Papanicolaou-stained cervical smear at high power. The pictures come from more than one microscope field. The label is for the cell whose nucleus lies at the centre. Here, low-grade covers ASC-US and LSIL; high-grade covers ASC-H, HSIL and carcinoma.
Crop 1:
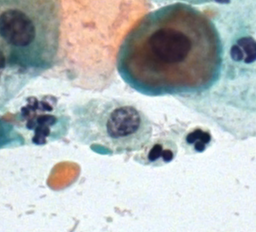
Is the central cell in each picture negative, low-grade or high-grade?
Interpretation: negative (NILM).
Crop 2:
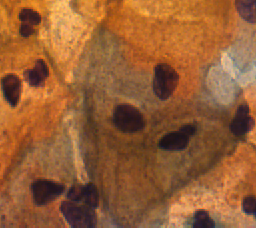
Read as negative (NILM).
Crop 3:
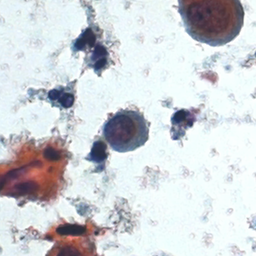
Negative (NILM).